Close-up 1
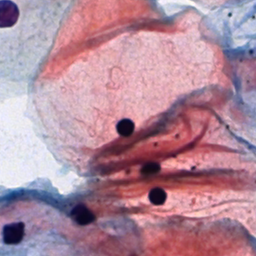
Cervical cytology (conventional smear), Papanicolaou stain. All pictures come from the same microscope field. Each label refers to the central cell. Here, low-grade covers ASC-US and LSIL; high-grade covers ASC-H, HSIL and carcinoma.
Classified as negative (NILM).
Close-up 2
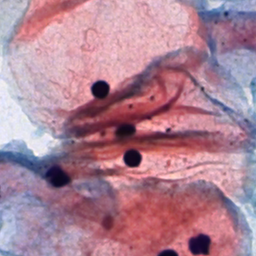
Negative (NILM).